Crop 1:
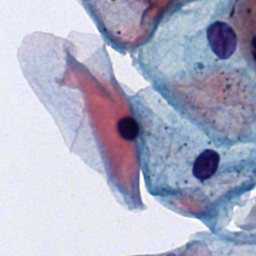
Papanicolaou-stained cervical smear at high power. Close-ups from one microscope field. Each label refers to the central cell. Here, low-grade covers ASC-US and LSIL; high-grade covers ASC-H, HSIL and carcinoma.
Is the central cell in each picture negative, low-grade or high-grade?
Seen here: NILM.
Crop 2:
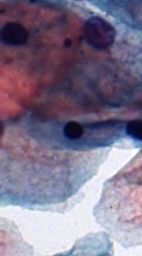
Seen here: NILM.